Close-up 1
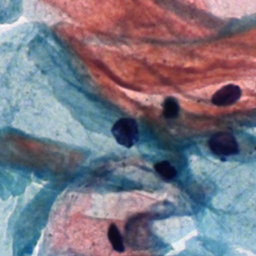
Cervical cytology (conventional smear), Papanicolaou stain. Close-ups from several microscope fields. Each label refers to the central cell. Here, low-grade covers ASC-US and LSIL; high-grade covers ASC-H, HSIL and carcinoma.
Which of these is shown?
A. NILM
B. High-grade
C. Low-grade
A. NILM
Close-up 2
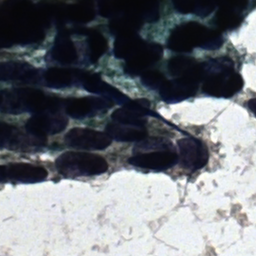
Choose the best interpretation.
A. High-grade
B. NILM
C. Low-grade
A. High-grade
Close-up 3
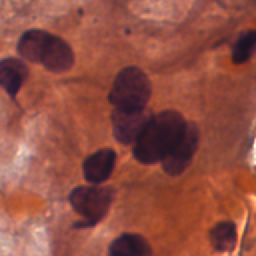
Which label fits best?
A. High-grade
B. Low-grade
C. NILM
B. Low-grade